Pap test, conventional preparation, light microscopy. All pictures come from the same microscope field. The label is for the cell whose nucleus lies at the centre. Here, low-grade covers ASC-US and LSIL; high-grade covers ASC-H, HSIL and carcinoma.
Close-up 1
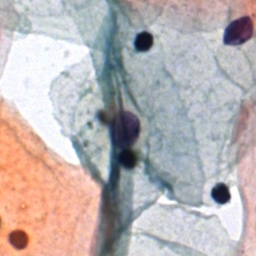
Read as negative (NILM).
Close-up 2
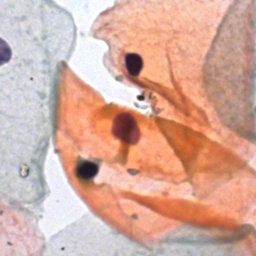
Interpretation: negative (NILM).
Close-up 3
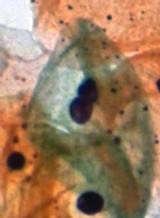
Seen here: negative (NILM).
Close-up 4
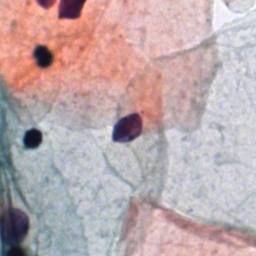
Read as negative (NILM).
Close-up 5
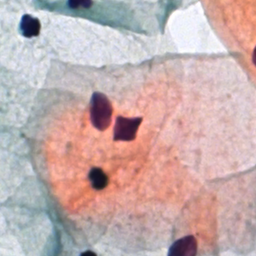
Negative (NILM).
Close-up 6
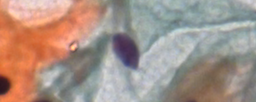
Read as negative (NILM).
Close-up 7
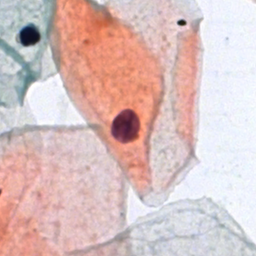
Seen here: negative (NILM).
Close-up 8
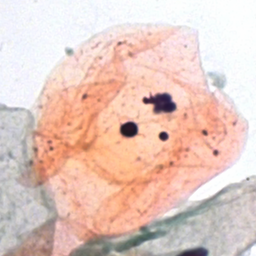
Classified as negative (NILM).